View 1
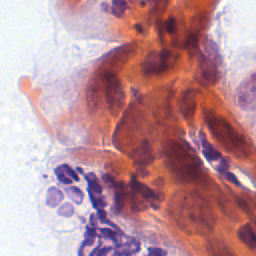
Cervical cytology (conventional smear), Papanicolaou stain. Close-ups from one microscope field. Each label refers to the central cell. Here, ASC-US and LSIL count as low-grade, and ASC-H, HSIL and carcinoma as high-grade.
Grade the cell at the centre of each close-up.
Interpretation: low-grade range, ASC-US to LSIL.
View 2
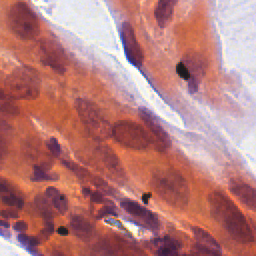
Seen here: low-grade range, ASC-US to LSIL.
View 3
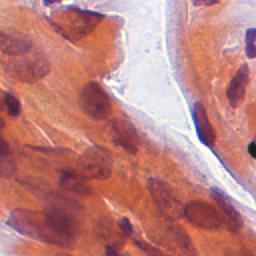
Interpretation: low-grade range, ASC-US to LSIL.
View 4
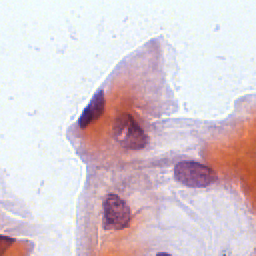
Read as low-grade range, ASC-US to LSIL.
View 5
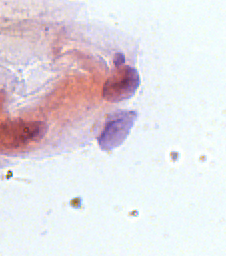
Seen here: low-grade range, ASC-US to LSIL.